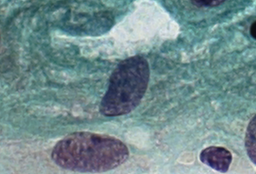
Conventional Pap smear, Papanicolaou stain, 40x objective.
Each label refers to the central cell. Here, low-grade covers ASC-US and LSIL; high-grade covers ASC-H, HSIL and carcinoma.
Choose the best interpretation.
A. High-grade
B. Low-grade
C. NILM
B. Low-grade